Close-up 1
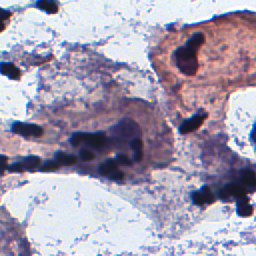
Cervical cytology (conventional smear), Papanicolaou stain.
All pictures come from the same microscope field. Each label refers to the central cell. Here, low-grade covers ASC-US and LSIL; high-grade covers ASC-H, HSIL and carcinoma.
Interpretation: NILM.
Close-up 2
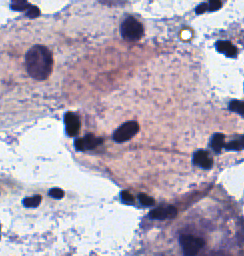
NILM.
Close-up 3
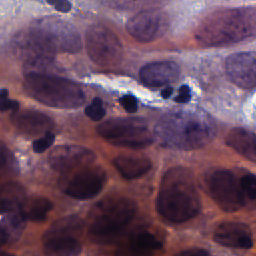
Interpretation: high-grade.
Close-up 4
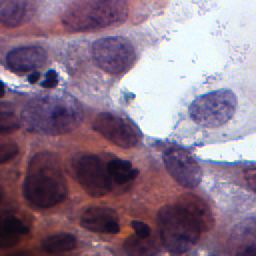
Read as high-grade.